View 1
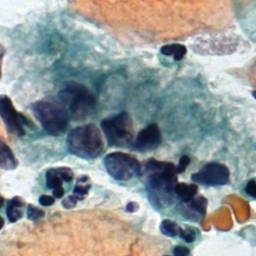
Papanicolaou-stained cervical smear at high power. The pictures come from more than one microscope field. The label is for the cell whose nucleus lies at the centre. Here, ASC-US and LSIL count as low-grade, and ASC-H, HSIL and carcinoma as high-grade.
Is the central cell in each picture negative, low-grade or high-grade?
Interpretation: negative for intraepithelial lesion or malignancy (NILM).
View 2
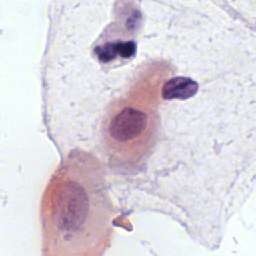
Read as low-grade.
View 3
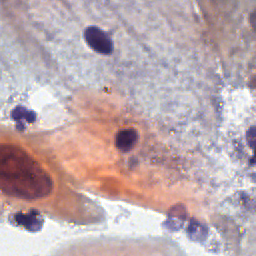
Classified as negative for intraepithelial lesion or malignancy (NILM).
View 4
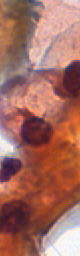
Read as negative for intraepithelial lesion or malignancy (NILM).
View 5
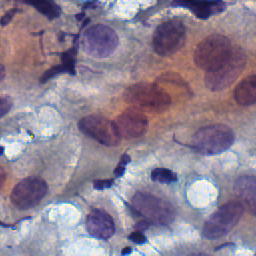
Classified as negative for intraepithelial lesion or malignancy (NILM).